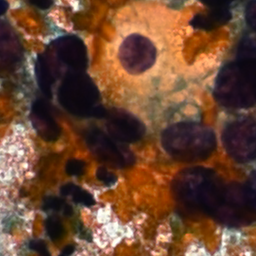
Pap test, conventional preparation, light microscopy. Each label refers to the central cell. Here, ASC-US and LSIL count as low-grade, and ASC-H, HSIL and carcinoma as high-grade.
Grade: high-grade range, ASC-H to squamous cell carcinoma